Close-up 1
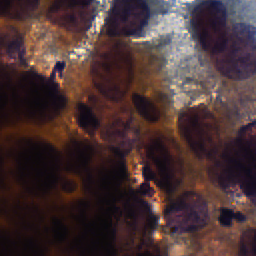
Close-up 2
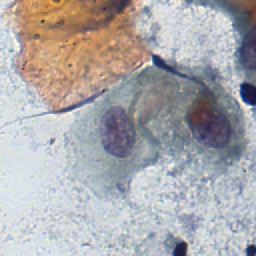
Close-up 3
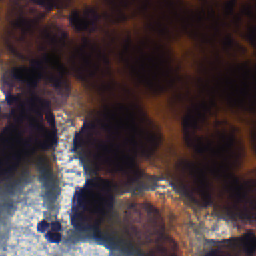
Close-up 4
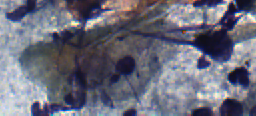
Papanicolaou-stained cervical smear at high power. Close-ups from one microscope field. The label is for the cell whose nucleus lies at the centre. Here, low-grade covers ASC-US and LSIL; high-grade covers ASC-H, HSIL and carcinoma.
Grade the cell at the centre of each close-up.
Close-up 1: high-grade squamous abnormality (ASC-H, HSIL or carcinoma)
Close-up 2: low-grade (ASC-US or LSIL)
Close-up 3: high-grade squamous abnormality (ASC-H, HSIL or carcinoma)
Close-up 4: NILM